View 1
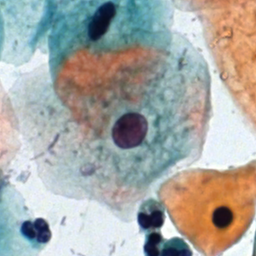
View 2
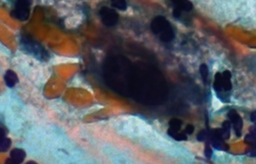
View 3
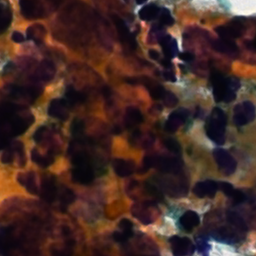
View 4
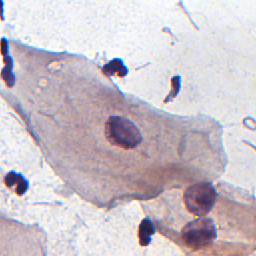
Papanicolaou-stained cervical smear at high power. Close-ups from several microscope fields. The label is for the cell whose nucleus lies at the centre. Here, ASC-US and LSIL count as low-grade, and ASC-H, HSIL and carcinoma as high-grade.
{"view_1": "NILM", "view_2": "high-grade", "view_3": "high-grade", "view_4": "NILM"}